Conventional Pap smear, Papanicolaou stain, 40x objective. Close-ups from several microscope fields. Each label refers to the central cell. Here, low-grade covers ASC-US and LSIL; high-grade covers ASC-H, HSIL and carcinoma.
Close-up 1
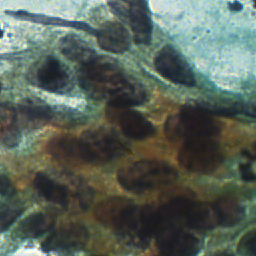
High-grade.
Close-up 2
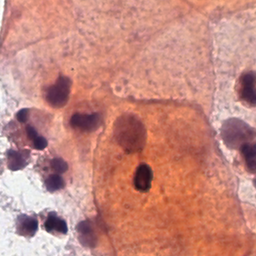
NILM.
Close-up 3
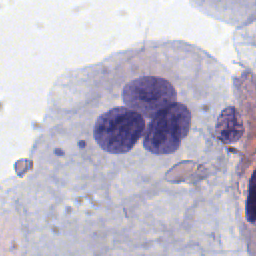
Seen here: atypical or low-grade squamous change (ASC-US or LSIL).
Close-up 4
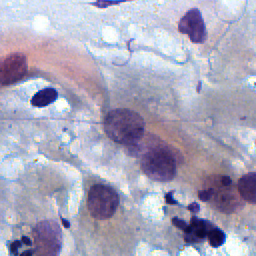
Interpretation: NILM.
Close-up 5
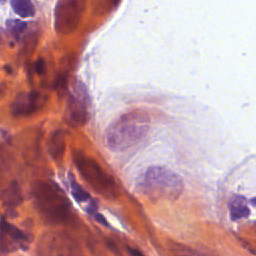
Read as atypical or low-grade squamous change (ASC-US or LSIL).